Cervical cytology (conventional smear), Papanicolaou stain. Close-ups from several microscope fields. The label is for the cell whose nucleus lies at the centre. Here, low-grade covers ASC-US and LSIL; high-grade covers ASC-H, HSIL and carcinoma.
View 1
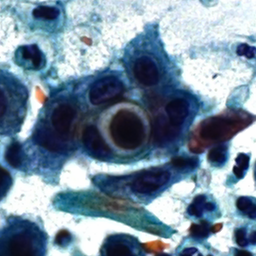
{"grade": "high-grade"}
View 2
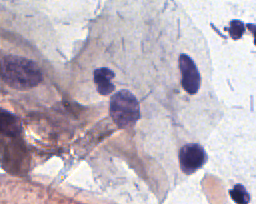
{"grade": "NILM"}
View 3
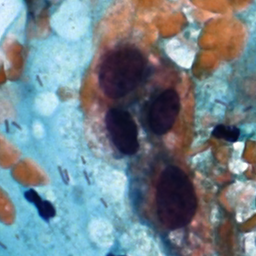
{"grade": "high-grade"}
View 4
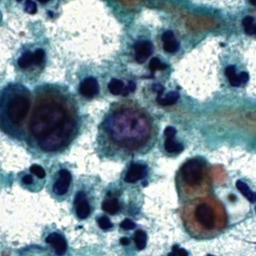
{"grade": "high-grade"}